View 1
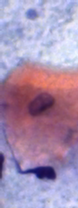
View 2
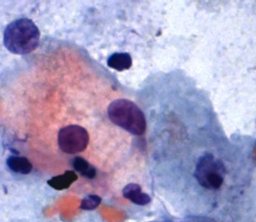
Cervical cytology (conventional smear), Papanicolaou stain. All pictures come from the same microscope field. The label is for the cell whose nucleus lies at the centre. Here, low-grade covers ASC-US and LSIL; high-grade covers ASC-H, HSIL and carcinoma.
View 1: negative (NILM)
View 2: negative (NILM)